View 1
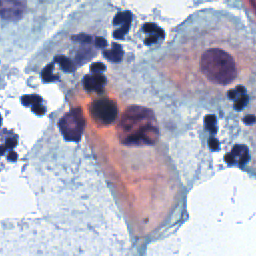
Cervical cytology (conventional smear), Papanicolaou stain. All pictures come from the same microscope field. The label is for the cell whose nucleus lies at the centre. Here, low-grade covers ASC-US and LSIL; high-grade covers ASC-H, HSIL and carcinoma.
Classified as low-grade range, ASC-US to LSIL.
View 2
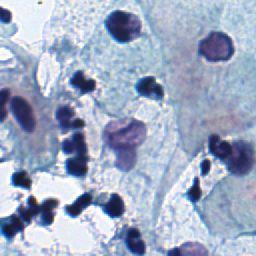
Interpretation: negative (NILM).
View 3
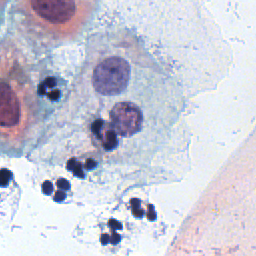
Read as negative (NILM).
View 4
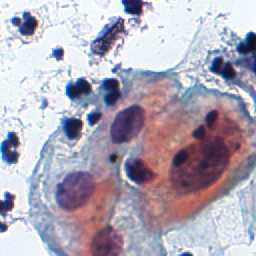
Negative (NILM).
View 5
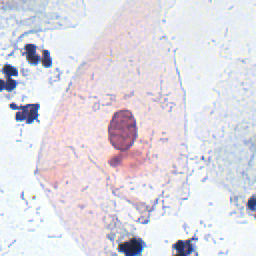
Classified as negative (NILM).
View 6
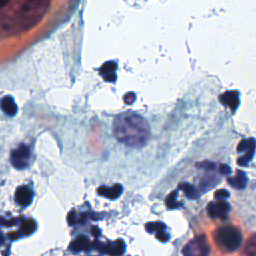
Negative (NILM).